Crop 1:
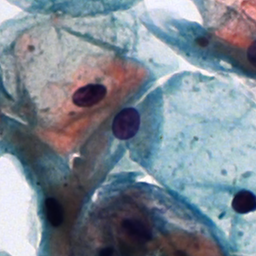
Papanicolaou-stained cervical smear at high power.
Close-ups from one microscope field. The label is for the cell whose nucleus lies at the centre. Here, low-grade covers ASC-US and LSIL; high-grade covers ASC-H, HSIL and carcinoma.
Grade: negative for intraepithelial lesion or malignancy (NILM)
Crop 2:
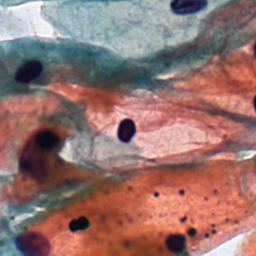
Grade: negative for intraepithelial lesion or malignancy (NILM)